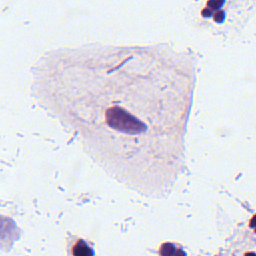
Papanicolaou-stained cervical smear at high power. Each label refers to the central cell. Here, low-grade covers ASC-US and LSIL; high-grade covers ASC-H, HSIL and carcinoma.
Read as negative for intraepithelial lesion or malignancy (NILM).